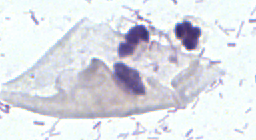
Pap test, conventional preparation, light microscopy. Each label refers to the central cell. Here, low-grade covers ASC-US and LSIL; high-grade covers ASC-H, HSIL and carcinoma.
{"grade": "NILM"}